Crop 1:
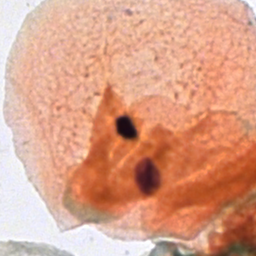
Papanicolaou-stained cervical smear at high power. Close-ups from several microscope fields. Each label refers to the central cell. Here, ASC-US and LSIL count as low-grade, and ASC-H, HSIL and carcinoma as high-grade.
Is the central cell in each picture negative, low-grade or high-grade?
Negative (NILM).
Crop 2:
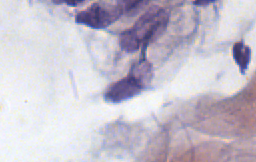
Read as negative (NILM).
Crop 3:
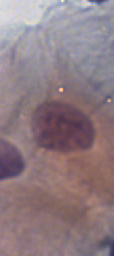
Interpretation: atypical or low-grade squamous change (ASC-US or LSIL).
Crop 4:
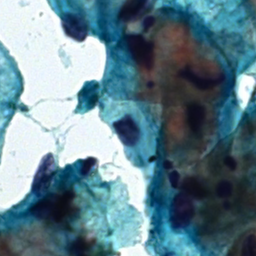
Seen here: negative (NILM).
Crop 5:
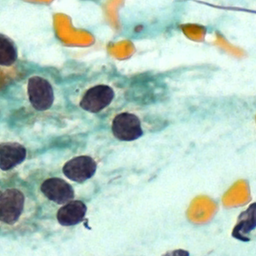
Seen here: negative (NILM).
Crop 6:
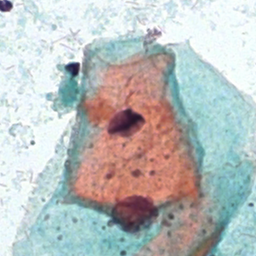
Interpretation: negative (NILM).